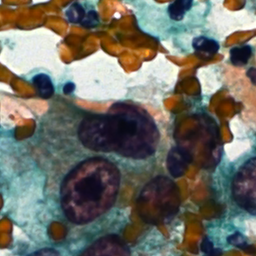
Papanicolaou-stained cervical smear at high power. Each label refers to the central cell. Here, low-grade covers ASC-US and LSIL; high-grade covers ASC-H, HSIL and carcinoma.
Seen here: high-grade.